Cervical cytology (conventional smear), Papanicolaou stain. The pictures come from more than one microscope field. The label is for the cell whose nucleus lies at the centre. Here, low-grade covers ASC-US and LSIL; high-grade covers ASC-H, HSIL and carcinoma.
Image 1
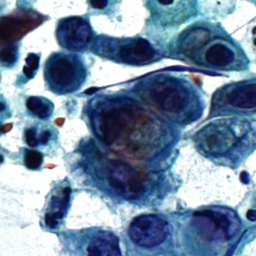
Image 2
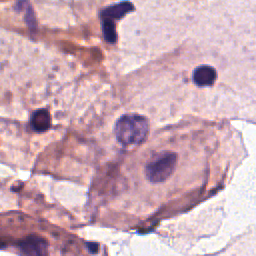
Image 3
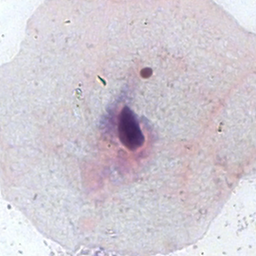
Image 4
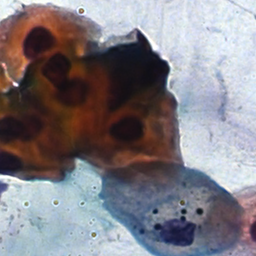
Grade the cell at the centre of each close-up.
Image 1: high-grade range, ASC-H to squamous cell carcinoma
Image 2: negative for intraepithelial lesion or malignancy (NILM)
Image 3: negative for intraepithelial lesion or malignancy (NILM)
Image 4: low-grade (ASC-US or LSIL)